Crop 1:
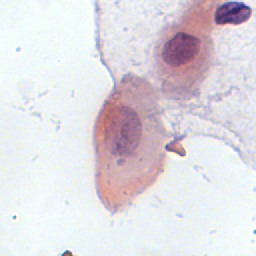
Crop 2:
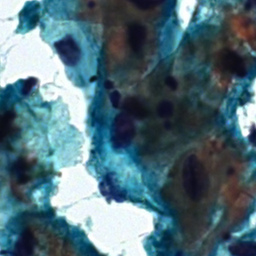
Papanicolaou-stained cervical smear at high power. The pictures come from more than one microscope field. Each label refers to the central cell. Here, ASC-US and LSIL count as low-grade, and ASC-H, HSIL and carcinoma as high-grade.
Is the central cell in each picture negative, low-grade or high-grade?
Crop 1: low-grade range, ASC-US to LSIL
Crop 2: negative (NILM)